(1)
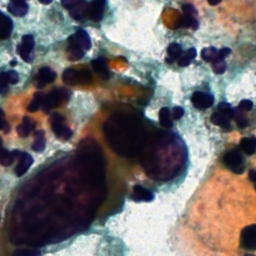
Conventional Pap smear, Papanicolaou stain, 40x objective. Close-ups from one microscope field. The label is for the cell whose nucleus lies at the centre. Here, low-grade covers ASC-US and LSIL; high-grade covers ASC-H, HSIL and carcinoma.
Grade: high-grade range, ASC-H to squamous cell carcinoma
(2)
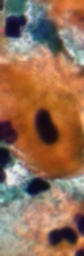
Grade: negative (NILM)
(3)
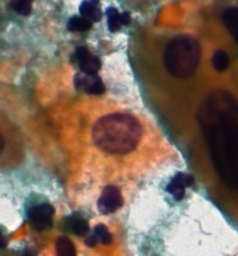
Grade: low-grade